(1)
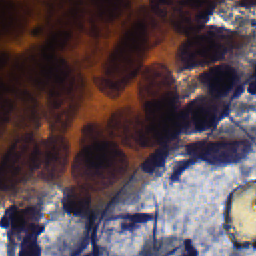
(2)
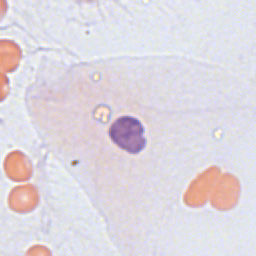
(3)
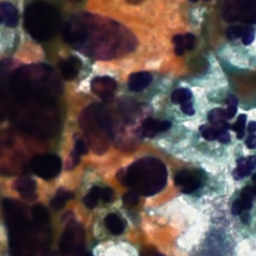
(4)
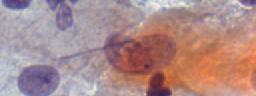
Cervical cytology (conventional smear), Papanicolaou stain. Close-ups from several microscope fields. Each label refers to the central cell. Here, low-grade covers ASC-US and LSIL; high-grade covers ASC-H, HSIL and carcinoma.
Image 1: high-grade range, ASC-H to squamous cell carcinoma
Image 2: NILM
Image 3: high-grade range, ASC-H to squamous cell carcinoma
Image 4: NILM